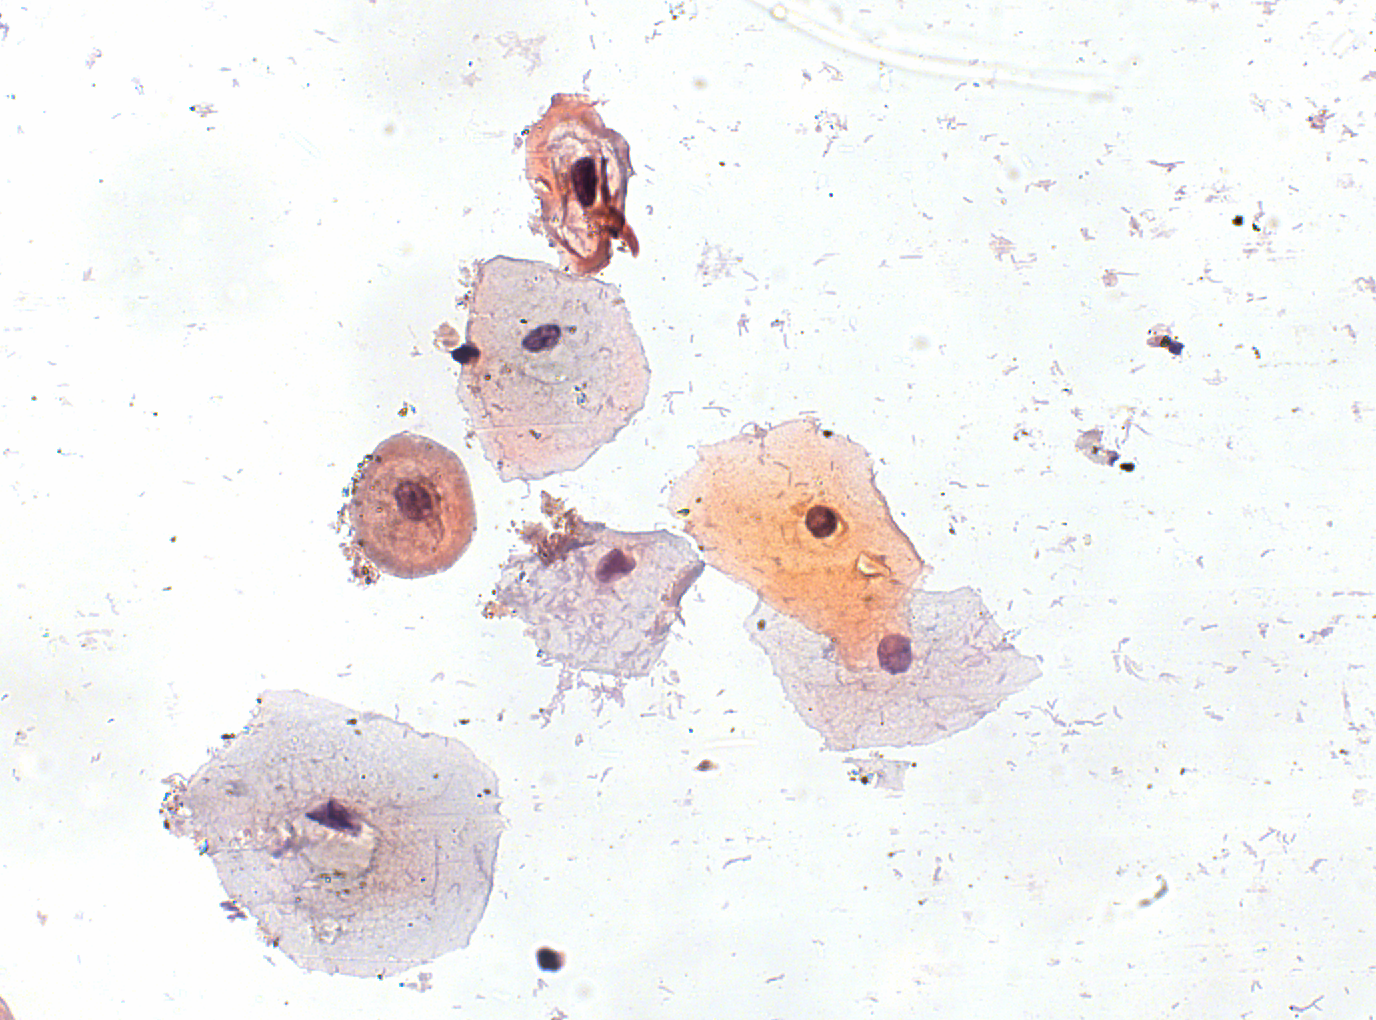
Conventional Pap smear, Papanicolaou stain, 40x objective.
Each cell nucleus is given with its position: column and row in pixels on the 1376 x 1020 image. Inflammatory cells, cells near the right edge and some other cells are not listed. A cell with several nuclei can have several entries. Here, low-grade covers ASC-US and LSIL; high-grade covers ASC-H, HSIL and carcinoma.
Low-grade at column 583, row 177
NILM at column 539, row 339
NILM at column 413, row 500
NILM at column 819, row 532
NILM at column 615, row 567
NILM at column 905, row 649
NILM at column 330, row 814
Listed nuclei by grade: 6 NILM and 1 low-grade.
Most severe finding listed: atypical or low-grade squamous change (ASC-US or LSIL).